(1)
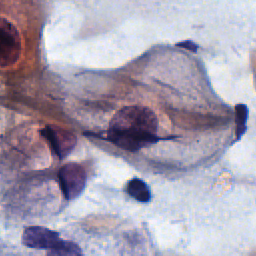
Cervical cytology (conventional smear), Papanicolaou stain.
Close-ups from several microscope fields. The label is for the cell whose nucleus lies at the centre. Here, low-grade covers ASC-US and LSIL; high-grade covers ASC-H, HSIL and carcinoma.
Grade: negative for intraepithelial lesion or malignancy (NILM)
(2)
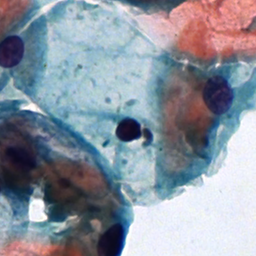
Grade: negative for intraepithelial lesion or malignancy (NILM)
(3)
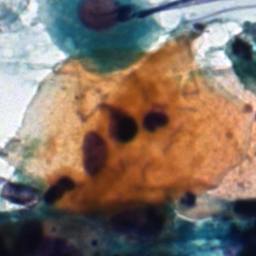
Grade: negative for intraepithelial lesion or malignancy (NILM)